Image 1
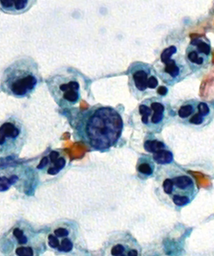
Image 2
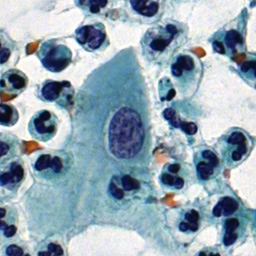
Papanicolaou-stained cervical smear at high power.
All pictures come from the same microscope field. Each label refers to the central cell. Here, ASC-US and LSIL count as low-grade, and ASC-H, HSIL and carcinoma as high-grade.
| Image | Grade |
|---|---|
| 1 | high-grade range, ASC-H to squamous cell carcinoma |
| 2 | low-grade (ASC-US or LSIL) |